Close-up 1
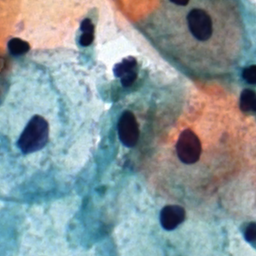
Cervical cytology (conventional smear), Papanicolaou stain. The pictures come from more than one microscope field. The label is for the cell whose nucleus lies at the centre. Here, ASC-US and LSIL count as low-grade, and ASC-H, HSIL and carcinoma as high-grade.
Seen here: negative (NILM).
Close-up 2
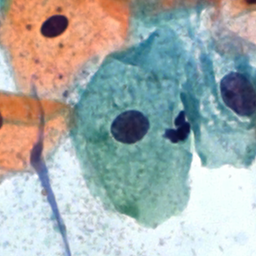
Classified as negative (NILM).
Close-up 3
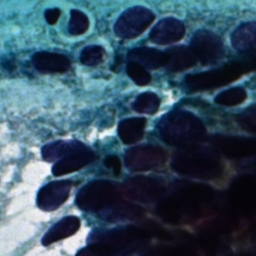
Interpretation: high-grade range, ASC-H to squamous cell carcinoma.
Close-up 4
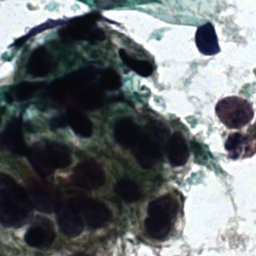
Interpretation: high-grade range, ASC-H to squamous cell carcinoma.
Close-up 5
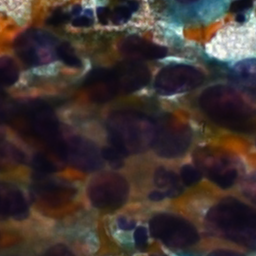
Interpretation: high-grade range, ASC-H to squamous cell carcinoma.
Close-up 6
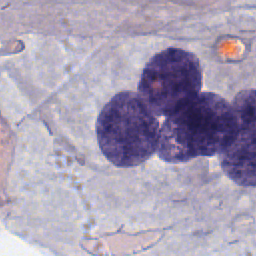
Interpretation: low-grade.